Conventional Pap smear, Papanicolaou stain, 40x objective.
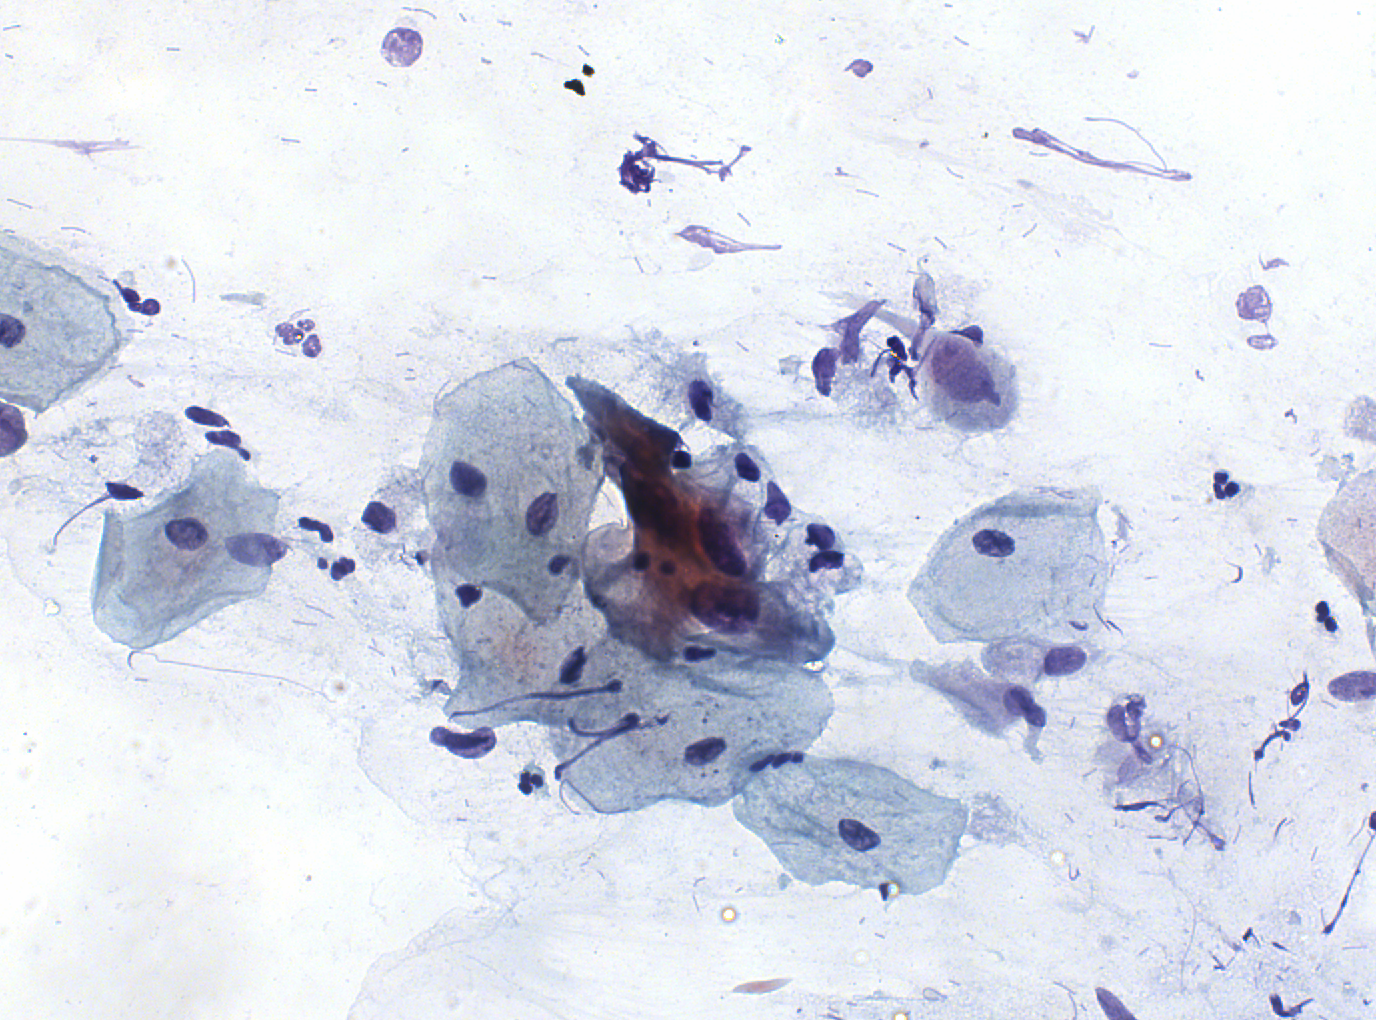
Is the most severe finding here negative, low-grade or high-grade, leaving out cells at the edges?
Atypical or low-grade squamous change (ASC-US or LSIL).
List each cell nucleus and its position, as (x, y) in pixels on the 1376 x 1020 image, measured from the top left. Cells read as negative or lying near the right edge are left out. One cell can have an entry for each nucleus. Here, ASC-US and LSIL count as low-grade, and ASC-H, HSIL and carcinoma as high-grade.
1. Low-grade: (955, 352)
2. Low-grade: (965, 383)
3. Low-grade: (645, 459)
4. Low-grade: (667, 519)
5. Low-grade: (727, 547)
6. Low-grade: (723, 607)